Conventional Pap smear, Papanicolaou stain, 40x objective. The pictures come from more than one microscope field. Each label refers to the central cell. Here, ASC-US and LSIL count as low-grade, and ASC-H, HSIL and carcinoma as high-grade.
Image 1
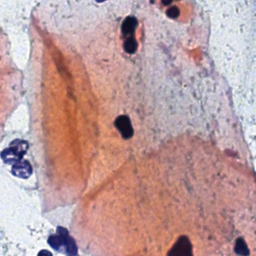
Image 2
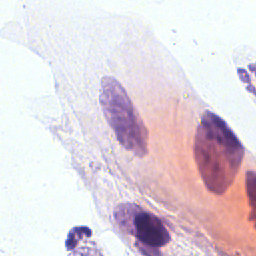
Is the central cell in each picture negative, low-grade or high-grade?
Image 1: negative for intraepithelial lesion or malignancy (NILM)
Image 2: low-grade range, ASC-US to LSIL